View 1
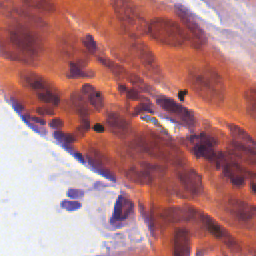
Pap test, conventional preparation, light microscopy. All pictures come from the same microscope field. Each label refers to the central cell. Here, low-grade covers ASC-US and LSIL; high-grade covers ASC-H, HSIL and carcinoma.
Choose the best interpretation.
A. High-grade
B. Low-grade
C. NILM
B. Low-grade
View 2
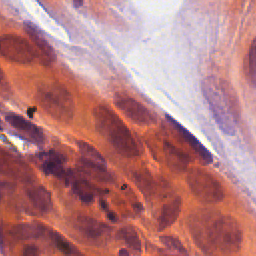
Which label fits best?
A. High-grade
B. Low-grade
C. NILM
B. Low-grade
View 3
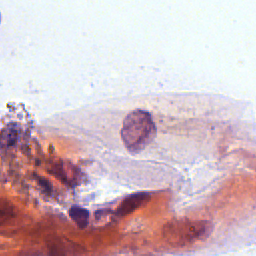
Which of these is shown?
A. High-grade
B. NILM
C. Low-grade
C. Low-grade